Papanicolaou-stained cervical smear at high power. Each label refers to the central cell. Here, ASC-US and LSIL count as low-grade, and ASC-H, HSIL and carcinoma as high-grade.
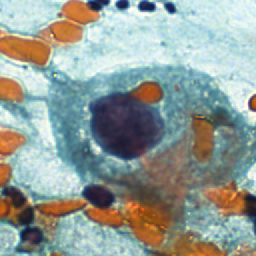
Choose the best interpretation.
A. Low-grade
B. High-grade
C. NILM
A. Low-grade